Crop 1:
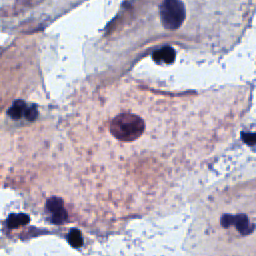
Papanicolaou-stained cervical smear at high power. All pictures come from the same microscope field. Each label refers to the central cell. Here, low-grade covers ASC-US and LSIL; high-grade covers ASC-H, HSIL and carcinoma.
Read as NILM.
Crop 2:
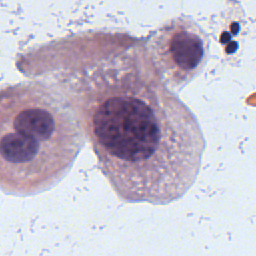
Read as atypical or low-grade squamous change (ASC-US or LSIL).
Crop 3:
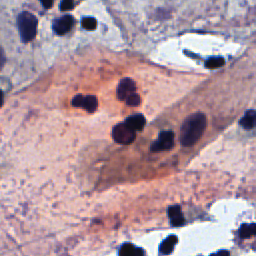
Interpretation: NILM.
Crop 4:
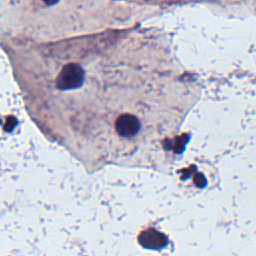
Classified as NILM.
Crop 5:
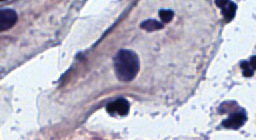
Seen here: NILM.
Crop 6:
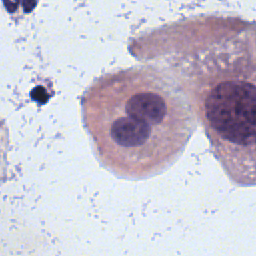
Read as NILM.